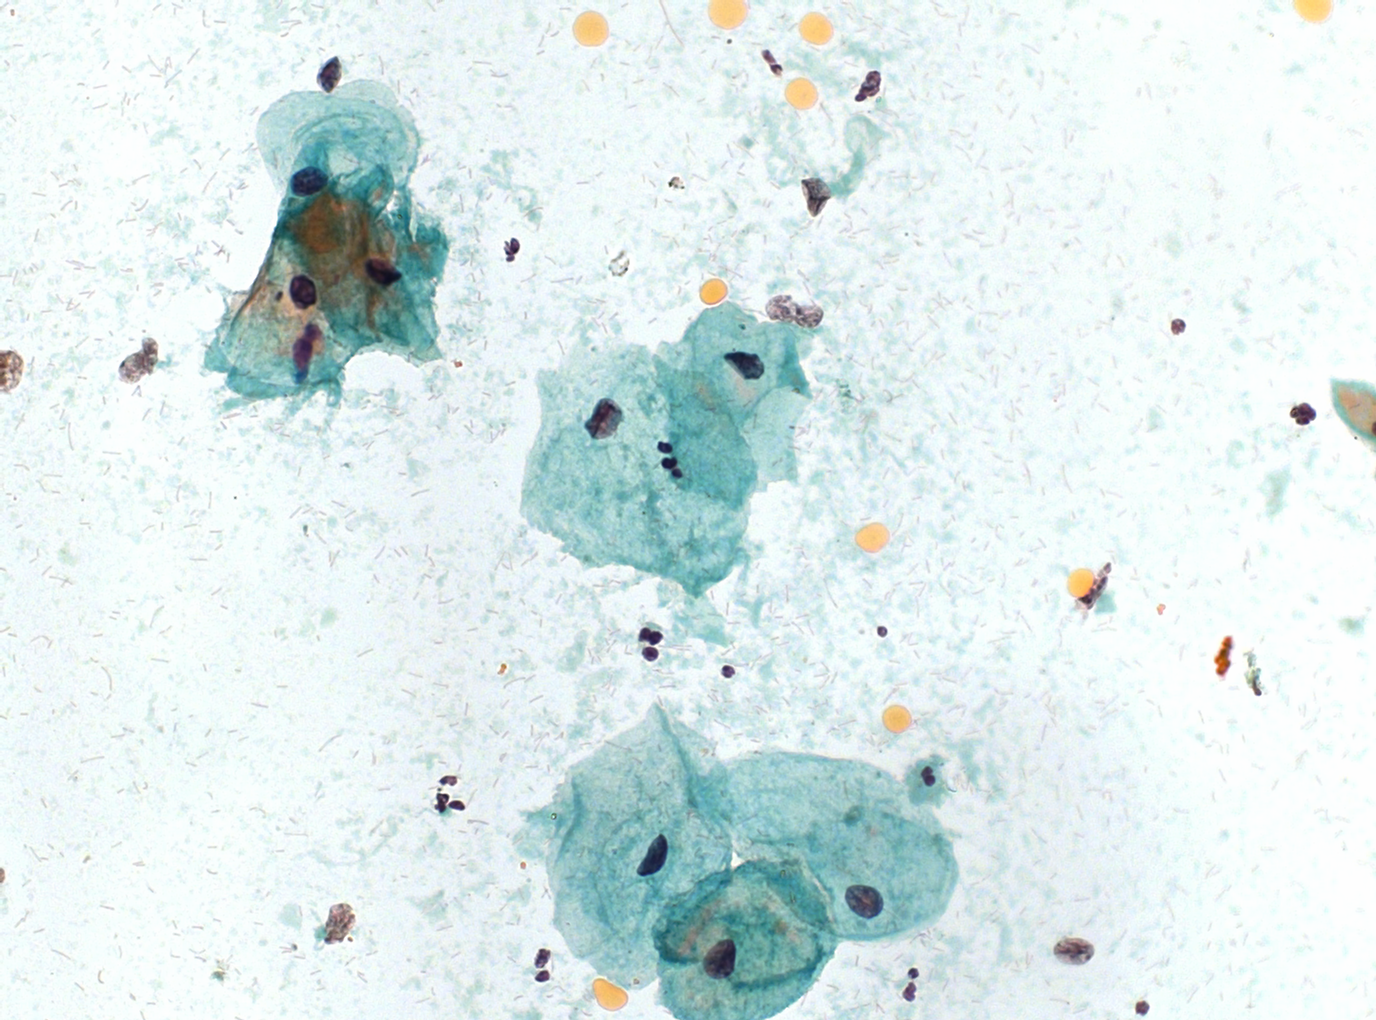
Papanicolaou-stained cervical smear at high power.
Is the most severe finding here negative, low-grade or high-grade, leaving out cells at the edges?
NILM.
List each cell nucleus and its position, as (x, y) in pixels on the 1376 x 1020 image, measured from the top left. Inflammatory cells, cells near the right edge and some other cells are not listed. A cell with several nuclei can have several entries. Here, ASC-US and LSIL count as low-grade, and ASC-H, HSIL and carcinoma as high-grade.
Negative (NILM): (314, 179); (387, 270); (297, 292); (749, 363); (604, 418); (655, 854); (864, 897); (724, 954)